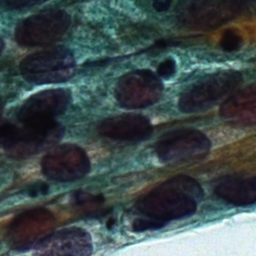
Pap test, conventional preparation, light microscopy.
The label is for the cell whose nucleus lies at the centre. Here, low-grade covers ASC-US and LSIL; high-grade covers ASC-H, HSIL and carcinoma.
High-grade (ASC-H or worse).